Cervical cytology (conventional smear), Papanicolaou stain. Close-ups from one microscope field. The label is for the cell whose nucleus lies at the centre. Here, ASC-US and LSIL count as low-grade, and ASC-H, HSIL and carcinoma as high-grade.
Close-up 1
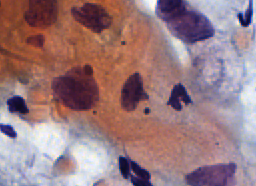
Negative for intraepithelial lesion or malignancy (NILM).
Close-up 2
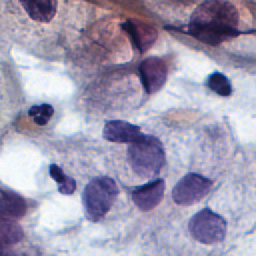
Interpretation: negative for intraepithelial lesion or malignancy (NILM).